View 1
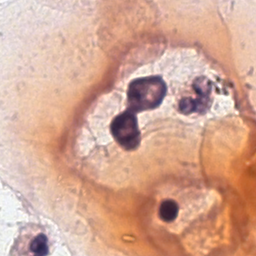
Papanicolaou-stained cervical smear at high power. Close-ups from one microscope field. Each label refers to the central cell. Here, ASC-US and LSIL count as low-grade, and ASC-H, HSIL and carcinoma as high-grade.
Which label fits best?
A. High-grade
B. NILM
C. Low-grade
C. Low-grade
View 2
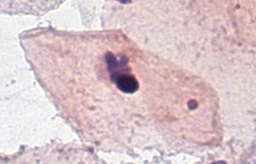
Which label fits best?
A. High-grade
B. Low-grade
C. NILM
C. NILM
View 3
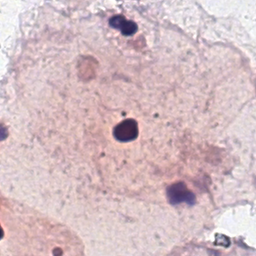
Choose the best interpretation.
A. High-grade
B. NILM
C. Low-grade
B. NILM